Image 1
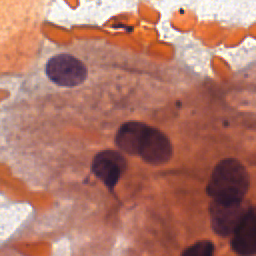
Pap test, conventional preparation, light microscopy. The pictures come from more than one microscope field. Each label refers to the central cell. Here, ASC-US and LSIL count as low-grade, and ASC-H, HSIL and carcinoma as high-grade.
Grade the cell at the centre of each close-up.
Negative for intraepithelial lesion or malignancy (NILM).
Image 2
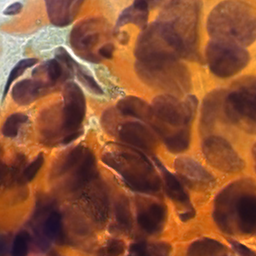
Classified as high-grade range, ASC-H to squamous cell carcinoma.
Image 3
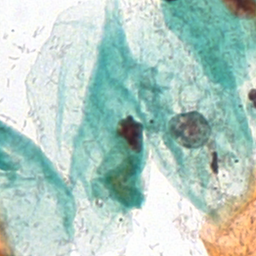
Seen here: negative for intraepithelial lesion or malignancy (NILM).
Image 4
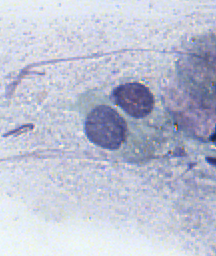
Interpretation: negative for intraepithelial lesion or malignancy (NILM).
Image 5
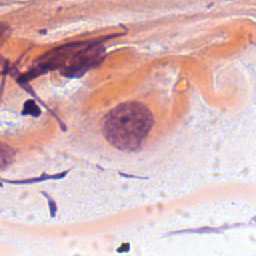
Low-grade.
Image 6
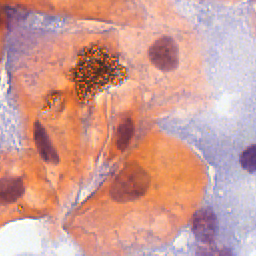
Negative for intraepithelial lesion or malignancy (NILM).